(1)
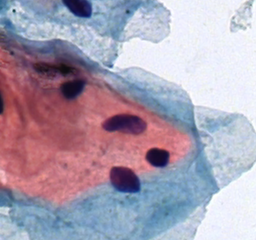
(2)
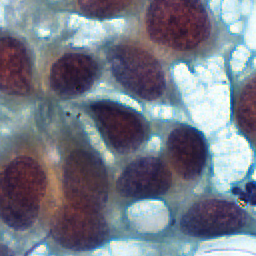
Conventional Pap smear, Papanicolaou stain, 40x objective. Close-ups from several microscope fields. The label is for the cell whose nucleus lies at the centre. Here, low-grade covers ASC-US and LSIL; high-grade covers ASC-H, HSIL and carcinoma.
Image 1: negative (NILM)
Image 2: high-grade range, ASC-H to squamous cell carcinoma